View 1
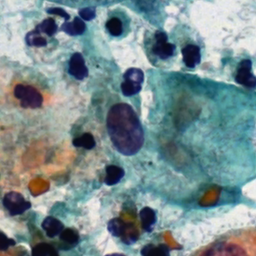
Cervical cytology (conventional smear), Papanicolaou stain.
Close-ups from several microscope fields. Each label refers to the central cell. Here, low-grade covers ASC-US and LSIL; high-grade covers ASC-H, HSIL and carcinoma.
Low-grade (ASC-US or LSIL).
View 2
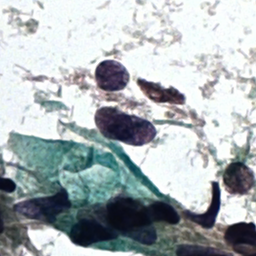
Classified as high-grade (ASC-H or worse).
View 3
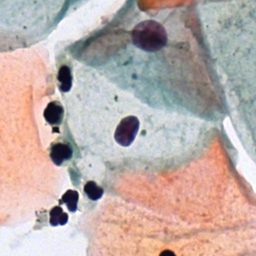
Read as negative (NILM).
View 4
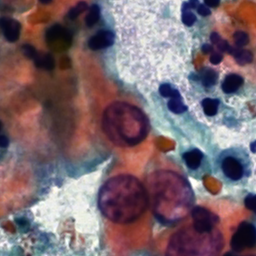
Read as high-grade (ASC-H or worse).
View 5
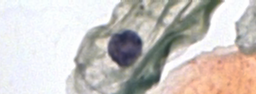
Seen here: negative (NILM).
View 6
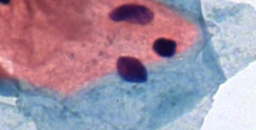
Classified as negative (NILM).